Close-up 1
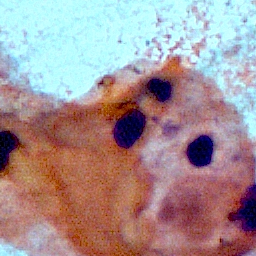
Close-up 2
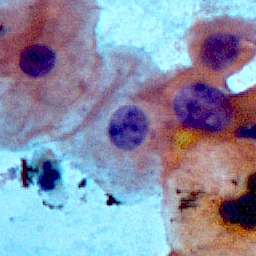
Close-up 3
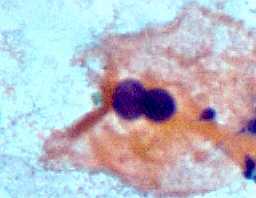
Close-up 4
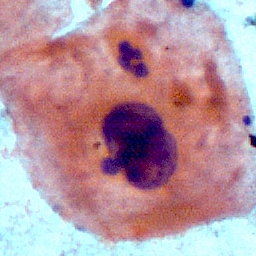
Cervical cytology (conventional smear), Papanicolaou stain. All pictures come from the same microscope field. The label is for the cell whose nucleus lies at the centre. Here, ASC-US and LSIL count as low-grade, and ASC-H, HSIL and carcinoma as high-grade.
Close-up 1: low-grade
Close-up 2: negative for intraepithelial lesion or malignancy (NILM)
Close-up 3: low-grade
Close-up 4: low-grade